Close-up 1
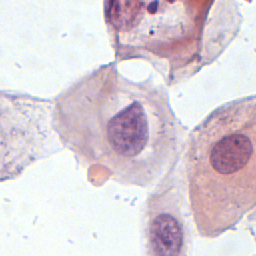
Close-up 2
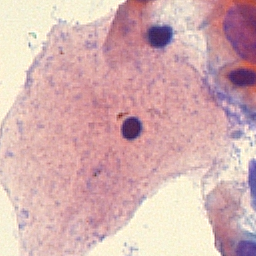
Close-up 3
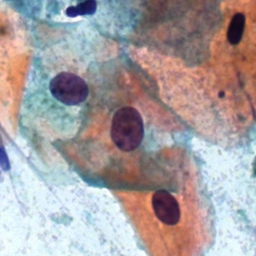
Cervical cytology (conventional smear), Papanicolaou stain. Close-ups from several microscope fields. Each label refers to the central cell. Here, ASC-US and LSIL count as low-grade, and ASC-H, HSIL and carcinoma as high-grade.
Close-up 1: low-grade range, ASC-US to LSIL
Close-up 2: negative (NILM)
Close-up 3: negative (NILM)